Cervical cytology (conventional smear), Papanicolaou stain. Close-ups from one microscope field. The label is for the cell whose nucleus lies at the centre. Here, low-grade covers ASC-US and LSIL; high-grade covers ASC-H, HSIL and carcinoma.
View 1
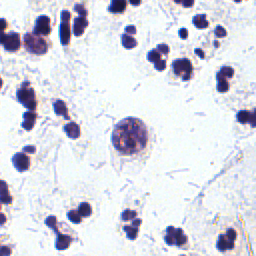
Read as negative (NILM).
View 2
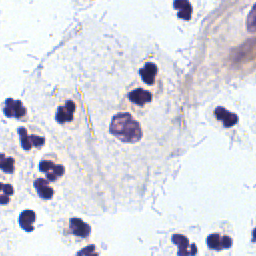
Seen here: negative (NILM).
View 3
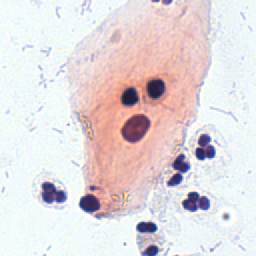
Seen here: negative (NILM).
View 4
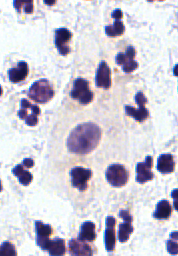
Interpretation: negative (NILM).
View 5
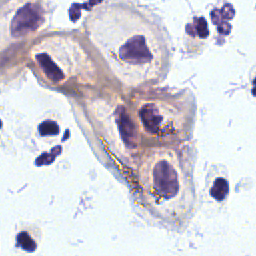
Seen here: low-grade.